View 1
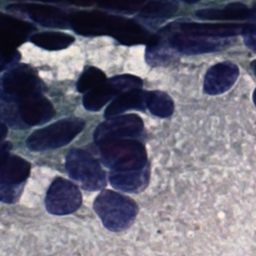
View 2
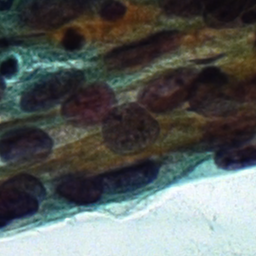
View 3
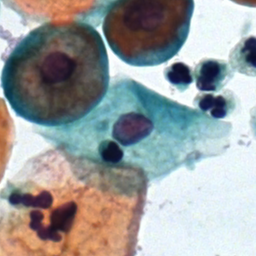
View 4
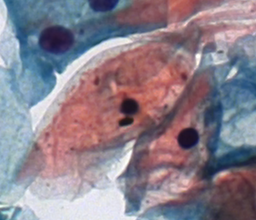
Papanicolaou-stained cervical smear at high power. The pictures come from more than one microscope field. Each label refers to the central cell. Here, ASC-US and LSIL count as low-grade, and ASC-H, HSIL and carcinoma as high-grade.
View 1: high-grade
View 2: high-grade
View 3: negative (NILM)
View 4: negative (NILM)